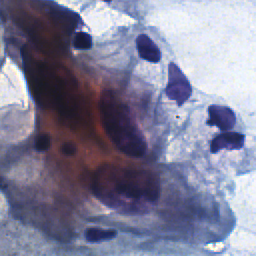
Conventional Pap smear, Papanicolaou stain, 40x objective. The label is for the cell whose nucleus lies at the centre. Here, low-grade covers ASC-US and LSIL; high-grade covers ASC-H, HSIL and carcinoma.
Seen here: low-grade range, ASC-US to LSIL.